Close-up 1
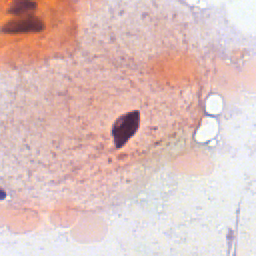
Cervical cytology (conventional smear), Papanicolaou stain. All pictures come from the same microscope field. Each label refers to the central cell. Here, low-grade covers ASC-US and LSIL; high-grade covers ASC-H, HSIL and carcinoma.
{"grade": "NILM"}
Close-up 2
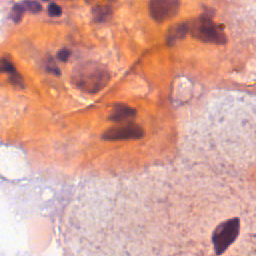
{"grade": "NILM"}
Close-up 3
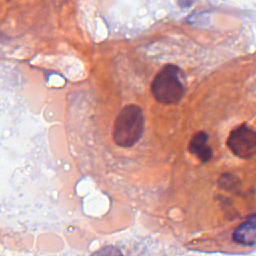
{"grade": "NILM"}
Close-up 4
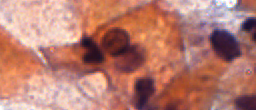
{"grade": "NILM"}